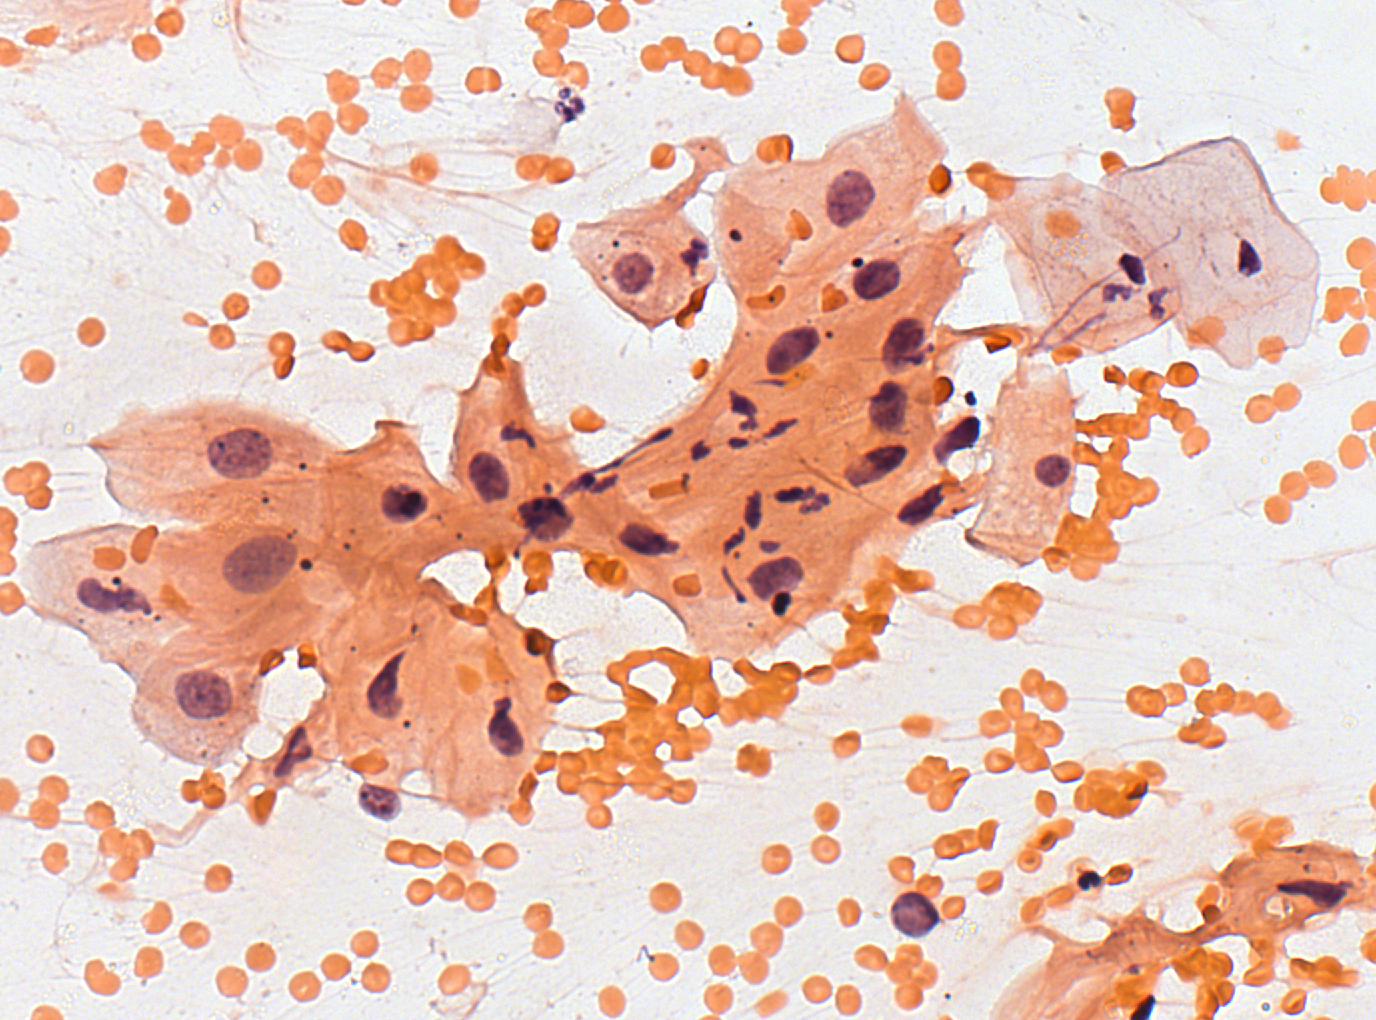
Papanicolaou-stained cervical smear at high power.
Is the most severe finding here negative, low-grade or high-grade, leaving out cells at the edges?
Low-grade range, ASC-US to LSIL.
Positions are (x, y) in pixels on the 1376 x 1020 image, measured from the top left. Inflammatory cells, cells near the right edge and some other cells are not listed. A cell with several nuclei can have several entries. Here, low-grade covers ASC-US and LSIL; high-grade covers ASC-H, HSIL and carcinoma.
1. Low-grade: (853, 186)
2. NILM: (634, 255)
3. NILM: (1118, 259)
4. NILM: (1243, 259)
5. Low-grade: (868, 277)
6. Low-grade: (895, 347)
7. Low-grade: (799, 349)
8. Low-grade: (890, 401)
9. Low-grade: (953, 435)
10. Low-grade: (252, 445)
11. Low-grade: (884, 465)
12. Low-grade: (493, 468)
13. NILM: (1045, 470)
14. Low-grade: (412, 496)
15. Low-grade: (922, 506)
16. Low-grade: (552, 517)
17. Low-grade: (652, 538)
18. Low-grade: (245, 568)
19. Low-grade: (777, 570)
20. Low-grade: (94, 596)
21. Low-grade: (140, 605)
22. Low-grade: (397, 691)
23. Low-grade: (188, 700)
24. Low-grade: (510, 731)
25. Low-grade: (299, 747)
26. NILM: (388, 795)
Listed nuclei by grade: 21 low-grade and 5 NILM.